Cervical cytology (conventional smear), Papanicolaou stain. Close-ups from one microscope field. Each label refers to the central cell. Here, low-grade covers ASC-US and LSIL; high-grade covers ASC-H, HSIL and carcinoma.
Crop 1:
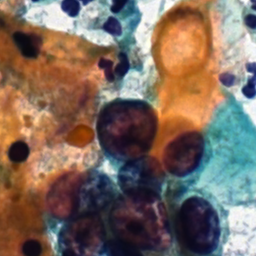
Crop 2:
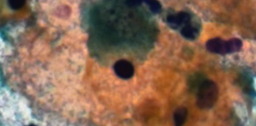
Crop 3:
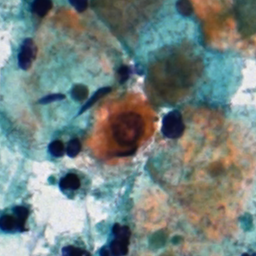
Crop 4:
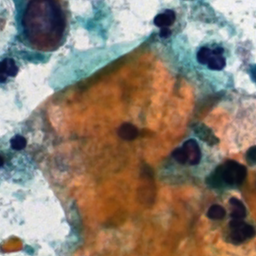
Crop 1: high-grade range, ASC-H to squamous cell carcinoma
Crop 2: negative for intraepithelial lesion or malignancy (NILM)
Crop 3: high-grade range, ASC-H to squamous cell carcinoma
Crop 4: negative for intraepithelial lesion or malignancy (NILM)